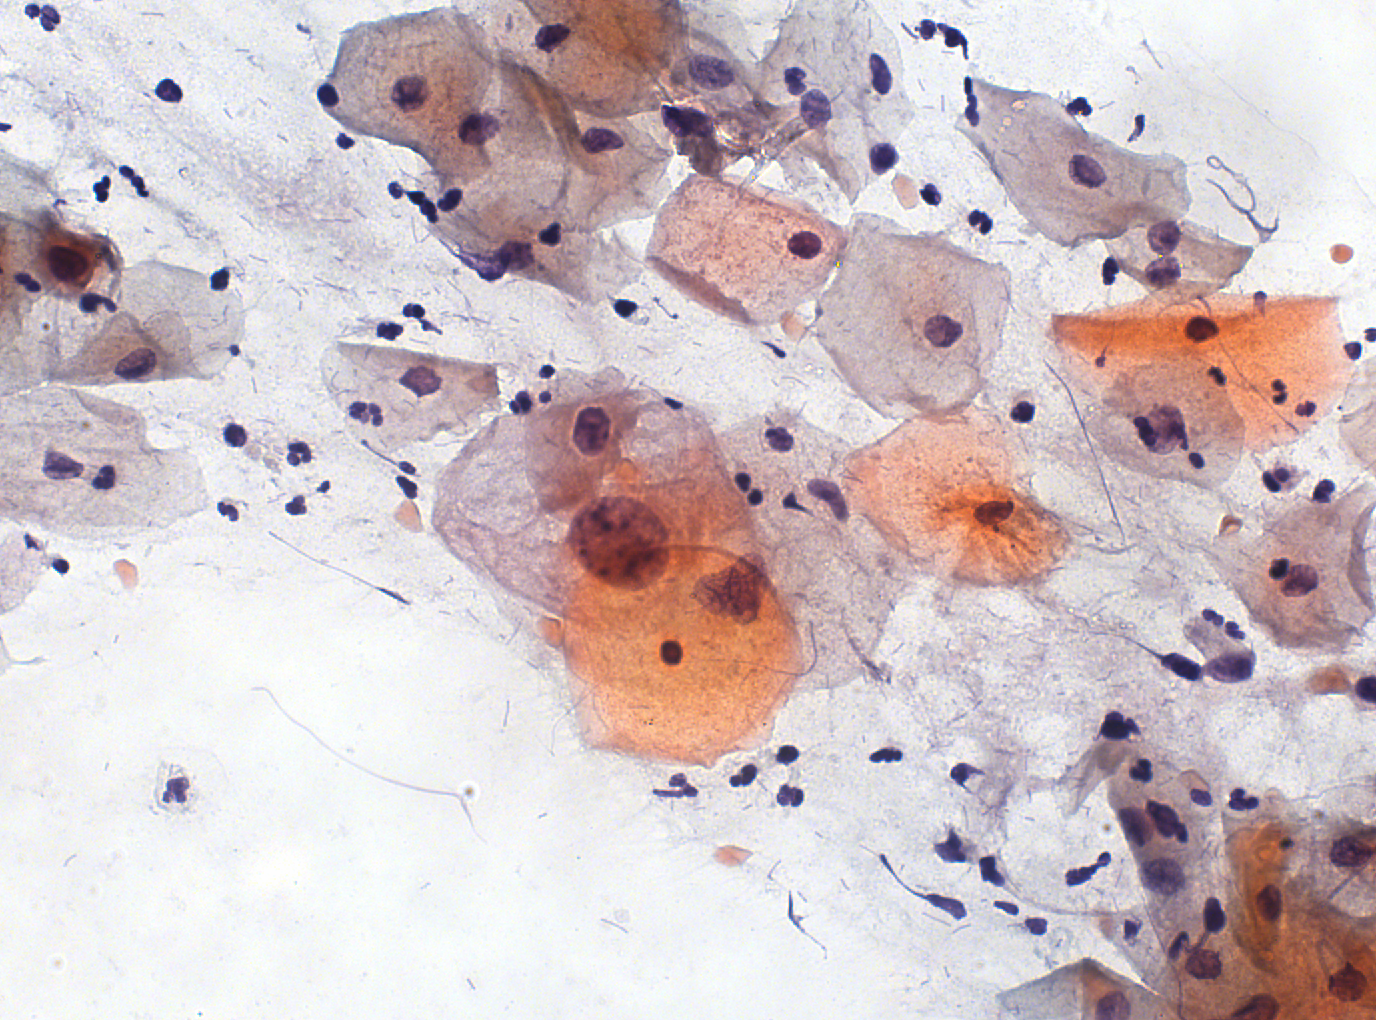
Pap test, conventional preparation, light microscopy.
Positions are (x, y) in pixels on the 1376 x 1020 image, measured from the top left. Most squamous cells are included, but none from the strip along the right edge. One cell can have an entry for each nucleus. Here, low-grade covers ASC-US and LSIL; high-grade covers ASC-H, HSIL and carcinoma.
Low-grade range, ASC-US to LSIL: (612, 542); (742, 588); (717, 592)
Negative for intraepithelial lesion or malignancy (NILM): (548, 47); (722, 65); (879, 68); (419, 78); (819, 102); (485, 120); (605, 127); (1092, 167); (1167, 238); (794, 239); (70, 252); (520, 252); (1162, 275); (945, 329); (1203, 330); (122, 360); (428, 378); (572, 434); (1173, 437); (70, 463); (835, 492); (989, 505); (669, 649); (1230, 662); (1167, 819); (1147, 827); (1163, 867); (1207, 959)
Listed nuclei by grade: 28 NILM and 3 low-grade.
Most severe finding listed: low-grade (ASC-US or LSIL).